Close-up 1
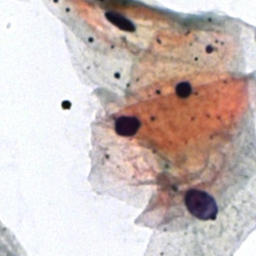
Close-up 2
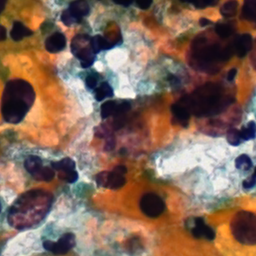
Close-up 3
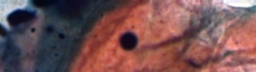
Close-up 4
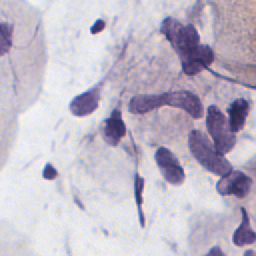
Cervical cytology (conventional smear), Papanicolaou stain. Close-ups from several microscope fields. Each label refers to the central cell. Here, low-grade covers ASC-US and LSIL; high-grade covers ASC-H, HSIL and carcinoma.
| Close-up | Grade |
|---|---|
| 1 | negative (NILM) |
| 2 | high-grade |
| 3 | negative (NILM) |
| 4 | negative (NILM) |